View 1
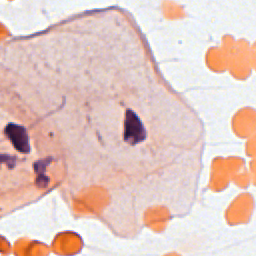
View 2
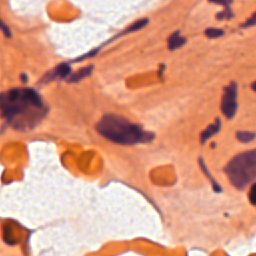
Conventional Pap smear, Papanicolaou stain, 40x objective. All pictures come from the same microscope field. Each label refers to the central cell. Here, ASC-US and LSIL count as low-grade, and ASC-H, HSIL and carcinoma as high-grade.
View 1: negative (NILM)
View 2: low-grade